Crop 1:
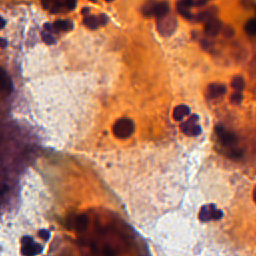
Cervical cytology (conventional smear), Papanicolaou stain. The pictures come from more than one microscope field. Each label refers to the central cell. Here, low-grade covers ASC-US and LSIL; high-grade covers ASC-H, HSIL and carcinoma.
{"grade": "NILM"}
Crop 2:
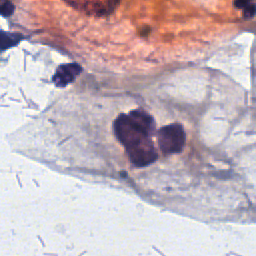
{"grade": "NILM"}
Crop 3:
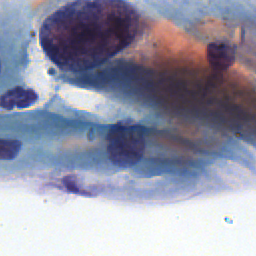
{"grade": "NILM"}
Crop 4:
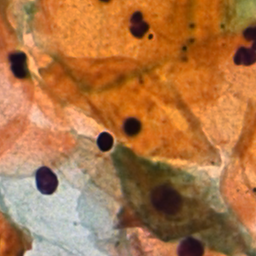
{"grade": "NILM"}